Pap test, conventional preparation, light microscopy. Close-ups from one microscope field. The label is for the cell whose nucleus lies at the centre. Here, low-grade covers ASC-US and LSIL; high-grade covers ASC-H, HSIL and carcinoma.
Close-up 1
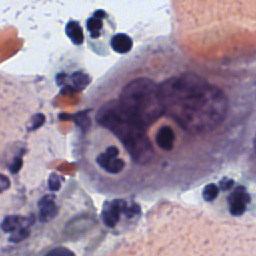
Read as low-grade (ASC-US or LSIL).
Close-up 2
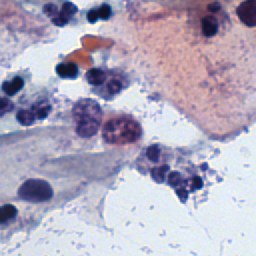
Classified as negative (NILM).
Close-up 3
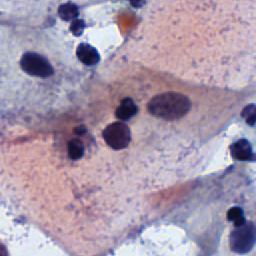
Interpretation: negative (NILM).
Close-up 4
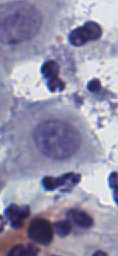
Interpretation: negative (NILM).
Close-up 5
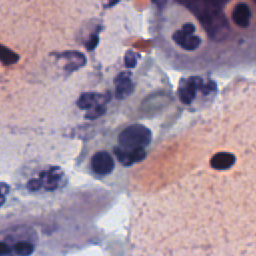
Seen here: negative (NILM).
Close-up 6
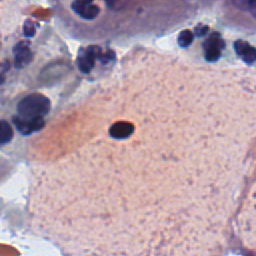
Classified as negative (NILM).
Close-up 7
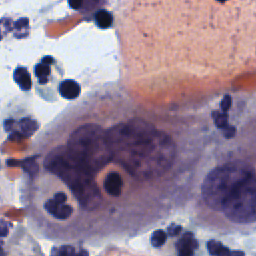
Seen here: low-grade (ASC-US or LSIL).
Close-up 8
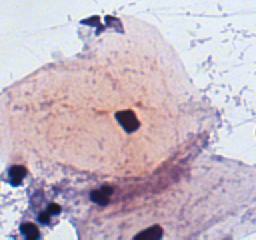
Interpretation: negative (NILM).